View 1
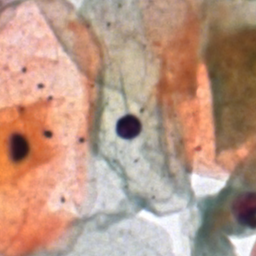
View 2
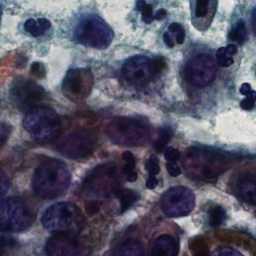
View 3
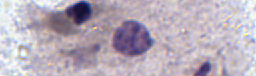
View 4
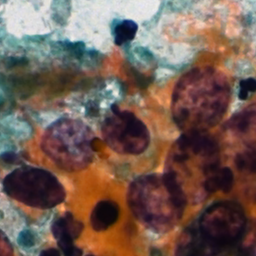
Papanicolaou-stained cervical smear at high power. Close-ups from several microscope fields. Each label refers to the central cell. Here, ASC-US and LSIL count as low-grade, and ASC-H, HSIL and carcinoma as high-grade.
{"view_1": "NILM", "view_2": "high-grade", "view_3": "NILM", "view_4": "high-grade"}